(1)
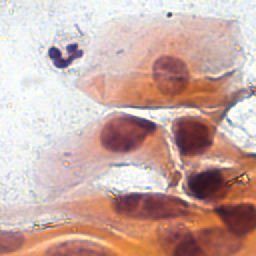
Papanicolaou-stained cervical smear at high power.
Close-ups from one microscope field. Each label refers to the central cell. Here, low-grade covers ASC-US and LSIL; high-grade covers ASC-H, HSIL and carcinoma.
Low-grade range, ASC-US to LSIL.
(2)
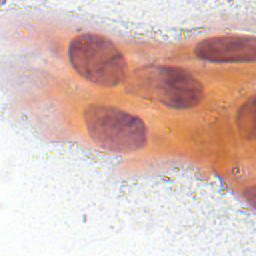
Interpretation: low-grade range, ASC-US to LSIL.
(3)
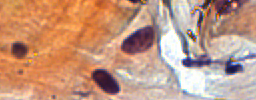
Classified as negative for intraepithelial lesion or malignancy (NILM).